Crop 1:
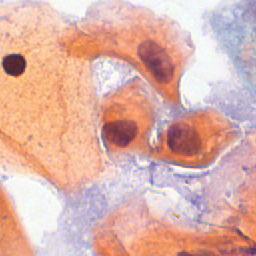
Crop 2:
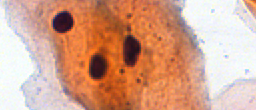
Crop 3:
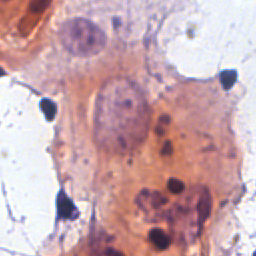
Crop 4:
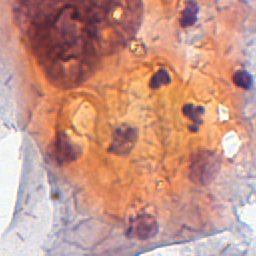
Papanicolaou-stained cervical smear at high power.
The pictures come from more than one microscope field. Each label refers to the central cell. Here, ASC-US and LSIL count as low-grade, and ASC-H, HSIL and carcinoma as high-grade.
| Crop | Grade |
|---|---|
| 1 | negative (NILM) |
| 2 | negative (NILM) |
| 3 | atypical or low-grade squamous change (ASC-US or LSIL) |
| 4 | negative (NILM) |